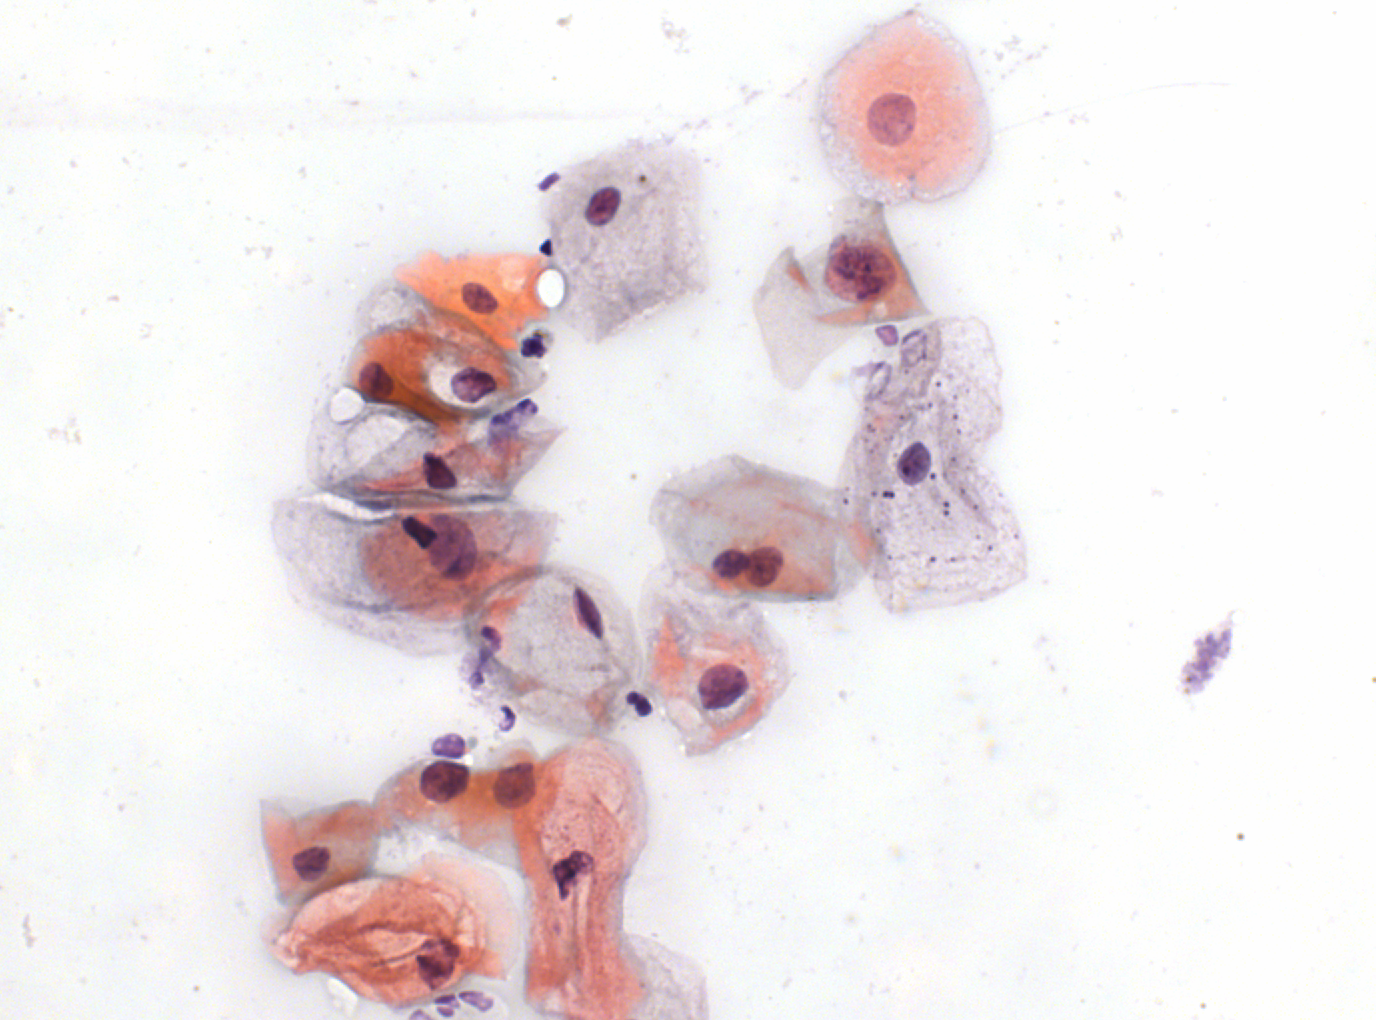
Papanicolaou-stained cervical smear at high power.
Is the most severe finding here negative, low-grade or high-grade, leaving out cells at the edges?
Low-grade range, ASC-US to LSIL.
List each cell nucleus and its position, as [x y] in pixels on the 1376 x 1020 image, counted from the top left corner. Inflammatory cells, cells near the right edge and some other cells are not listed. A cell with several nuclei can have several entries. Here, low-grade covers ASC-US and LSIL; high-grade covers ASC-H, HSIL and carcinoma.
- [889 111]: low-grade
- [603 205]: NILM
- [865 275]: low-grade
- [482 299]: NILM
- [375 379]: NILM
- [470 382]: low-grade
- [912 464]: NILM
- [435 471]: NILM
- [453 545]: low-grade
- [727 562]: NILM
- [765 562]: NILM
- [590 612]: NILM
- [727 687]: low-grade
- [440 778]: low-grade
- [520 780]: low-grade
- [313 859]: NILM
- [570 870]: low-grade
- [439 962]: low-grade